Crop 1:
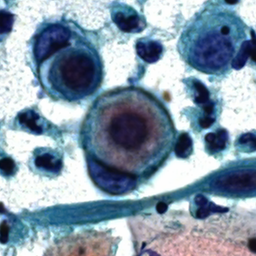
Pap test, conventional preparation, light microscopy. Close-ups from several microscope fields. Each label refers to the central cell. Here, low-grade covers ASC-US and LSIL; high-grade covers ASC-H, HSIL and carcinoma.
Read as high-grade range, ASC-H to squamous cell carcinoma.
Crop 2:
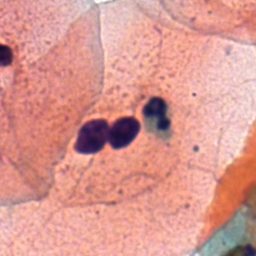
Read as atypical or low-grade squamous change (ASC-US or LSIL).
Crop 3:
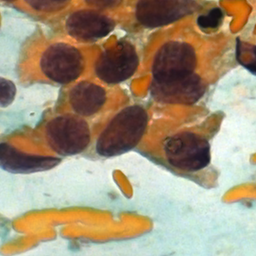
Seen here: high-grade range, ASC-H to squamous cell carcinoma.